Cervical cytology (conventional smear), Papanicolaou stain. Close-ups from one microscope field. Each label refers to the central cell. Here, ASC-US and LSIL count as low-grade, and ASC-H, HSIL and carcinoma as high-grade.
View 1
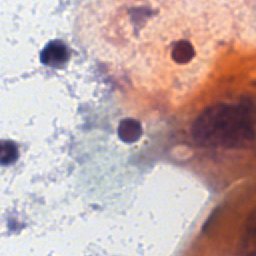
Interpretation: negative for intraepithelial lesion or malignancy (NILM).
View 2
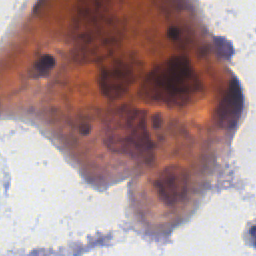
Read as low-grade.
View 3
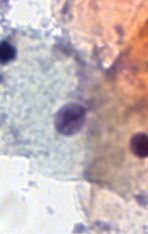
Seen here: negative for intraepithelial lesion or malignancy (NILM).
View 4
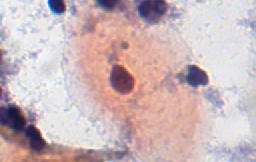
Negative for intraepithelial lesion or malignancy (NILM).
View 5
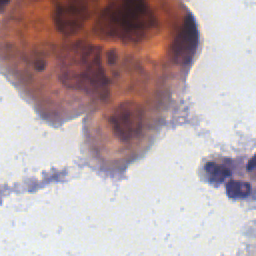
Read as negative for intraepithelial lesion or malignancy (NILM).
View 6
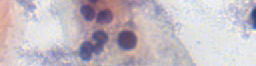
Classified as negative for intraepithelial lesion or malignancy (NILM).
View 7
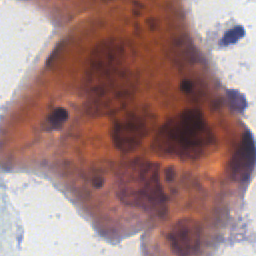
Seen here: low-grade.
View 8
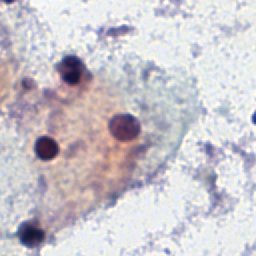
Seen here: negative for intraepithelial lesion or malignancy (NILM).